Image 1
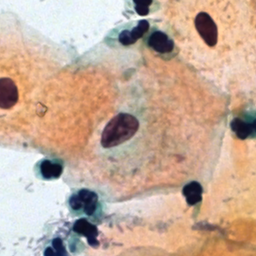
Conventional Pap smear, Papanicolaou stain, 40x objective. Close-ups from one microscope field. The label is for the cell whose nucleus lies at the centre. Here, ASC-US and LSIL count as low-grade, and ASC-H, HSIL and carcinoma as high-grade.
Negative (NILM).
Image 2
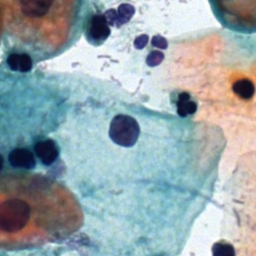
Read as negative (NILM).
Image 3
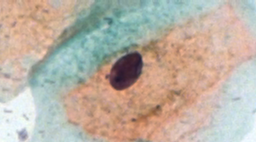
Negative (NILM).
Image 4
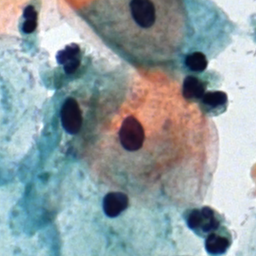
Seen here: negative (NILM).
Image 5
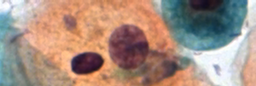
Negative (NILM).